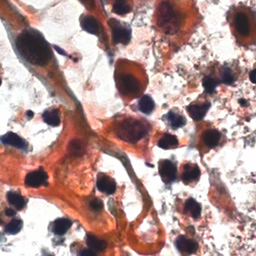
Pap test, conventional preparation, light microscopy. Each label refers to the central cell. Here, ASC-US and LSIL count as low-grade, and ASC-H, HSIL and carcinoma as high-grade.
Grade: high-grade